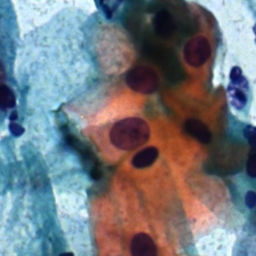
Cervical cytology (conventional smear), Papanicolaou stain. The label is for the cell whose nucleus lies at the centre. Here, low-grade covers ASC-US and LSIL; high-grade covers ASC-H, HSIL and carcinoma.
Interpretation: negative (NILM).